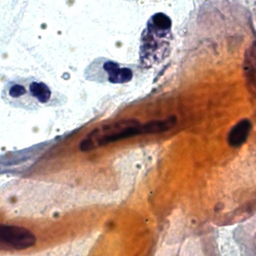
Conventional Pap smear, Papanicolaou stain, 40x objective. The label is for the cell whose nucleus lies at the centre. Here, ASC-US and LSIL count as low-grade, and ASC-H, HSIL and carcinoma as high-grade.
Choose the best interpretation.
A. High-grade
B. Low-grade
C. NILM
B. Low-grade